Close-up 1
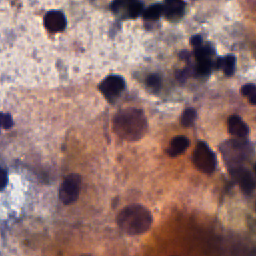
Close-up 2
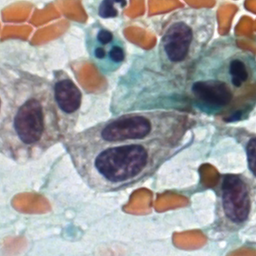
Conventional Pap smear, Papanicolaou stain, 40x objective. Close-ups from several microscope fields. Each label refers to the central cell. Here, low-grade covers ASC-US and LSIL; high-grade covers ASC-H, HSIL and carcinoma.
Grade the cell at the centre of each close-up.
Close-up 1: negative for intraepithelial lesion or malignancy (NILM)
Close-up 2: high-grade squamous abnormality (ASC-H, HSIL or carcinoma)